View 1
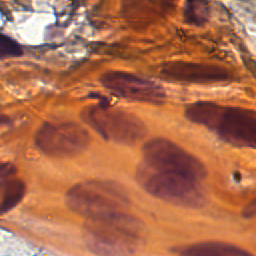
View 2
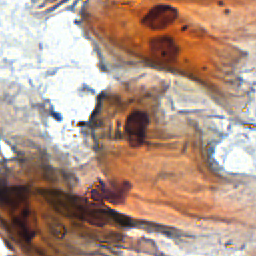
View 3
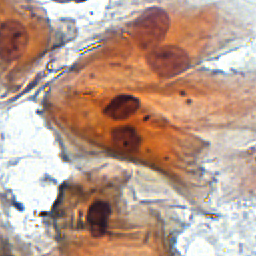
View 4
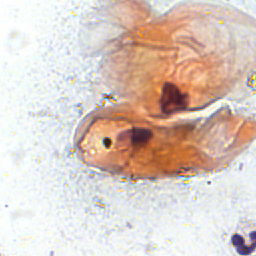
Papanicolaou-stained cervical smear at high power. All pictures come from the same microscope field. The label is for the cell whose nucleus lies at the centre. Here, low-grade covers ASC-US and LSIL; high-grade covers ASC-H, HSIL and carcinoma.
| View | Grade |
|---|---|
| 1 | low-grade (ASC-US or LSIL) |
| 2 | negative (NILM) |
| 3 | negative (NILM) |
| 4 | negative (NILM) |